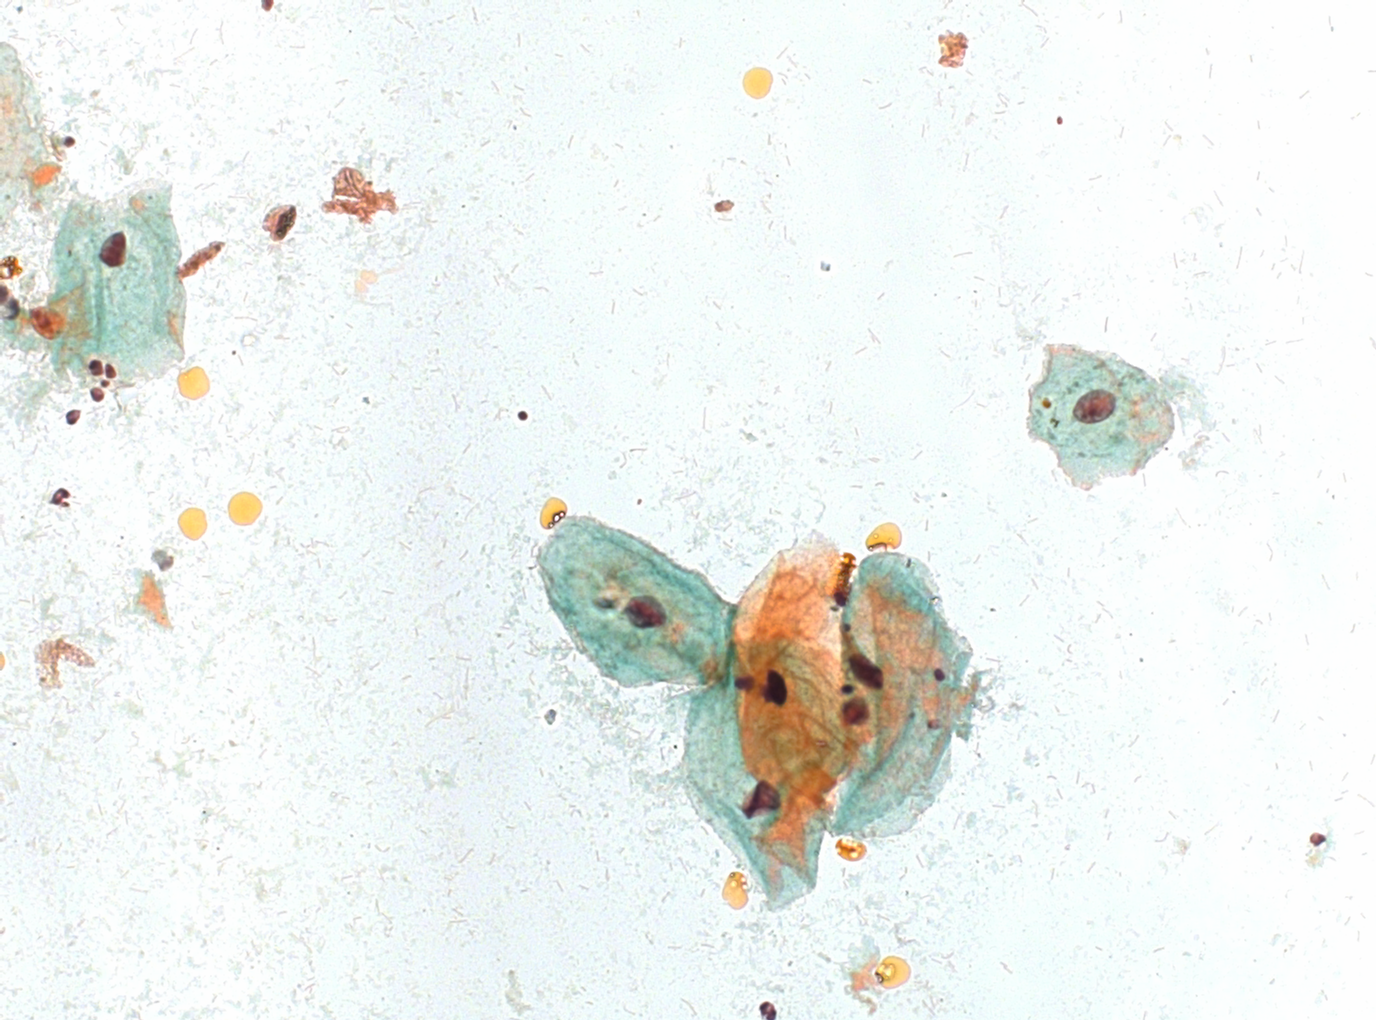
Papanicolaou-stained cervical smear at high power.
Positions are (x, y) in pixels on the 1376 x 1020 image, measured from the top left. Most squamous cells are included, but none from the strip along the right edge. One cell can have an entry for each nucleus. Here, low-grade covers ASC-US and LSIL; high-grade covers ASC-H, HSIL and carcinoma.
Negative for intraepithelial lesion or malignancy (NILM): (119, 250); (1090, 406); (643, 605); (864, 666); (782, 686); (862, 707); (767, 798)
Most severe finding listed: NILM.